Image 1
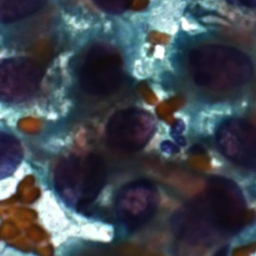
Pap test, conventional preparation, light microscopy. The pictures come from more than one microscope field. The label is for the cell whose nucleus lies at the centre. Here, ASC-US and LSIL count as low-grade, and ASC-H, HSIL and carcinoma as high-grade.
{"grade": "high-grade"}
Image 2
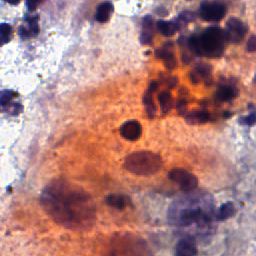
{"grade": "NILM"}